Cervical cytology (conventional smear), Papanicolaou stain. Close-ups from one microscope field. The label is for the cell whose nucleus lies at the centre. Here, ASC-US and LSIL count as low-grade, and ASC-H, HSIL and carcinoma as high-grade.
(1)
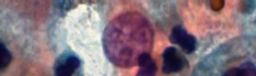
Seen here: high-grade.
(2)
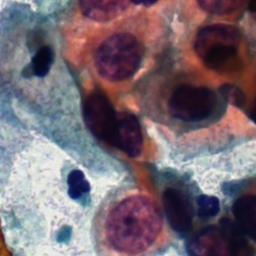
High-grade.
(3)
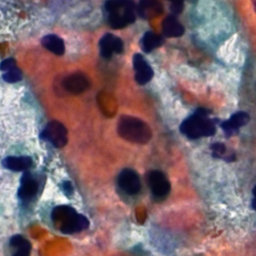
Classified as negative (NILM).